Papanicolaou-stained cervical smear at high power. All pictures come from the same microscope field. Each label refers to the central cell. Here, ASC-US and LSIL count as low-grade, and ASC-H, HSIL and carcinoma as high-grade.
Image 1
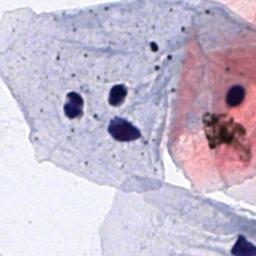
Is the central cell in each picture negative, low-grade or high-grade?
Classified as negative for intraepithelial lesion or malignancy (NILM).
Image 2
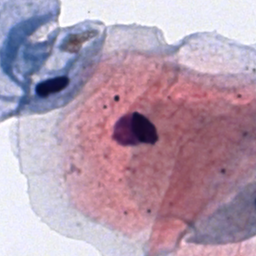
Classified as negative for intraepithelial lesion or malignancy (NILM).
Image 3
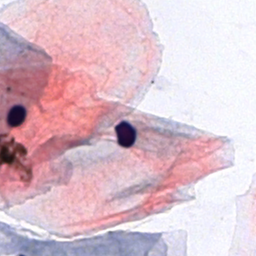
Read as negative for intraepithelial lesion or malignancy (NILM).
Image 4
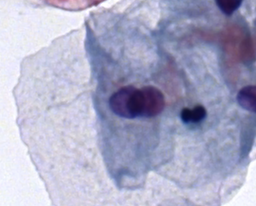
Interpretation: negative for intraepithelial lesion or malignancy (NILM).
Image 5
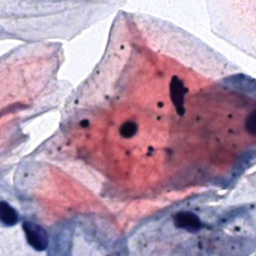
Negative for intraepithelial lesion or malignancy (NILM).
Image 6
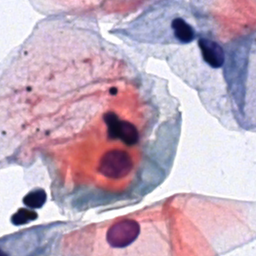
Seen here: negative for intraepithelial lesion or malignancy (NILM).
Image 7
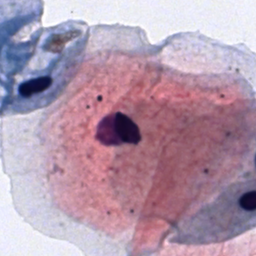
Read as negative for intraepithelial lesion or malignancy (NILM).
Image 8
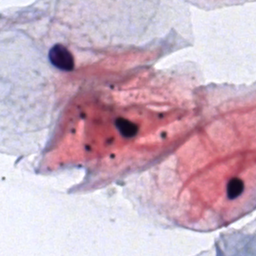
Classified as negative for intraepithelial lesion or malignancy (NILM).